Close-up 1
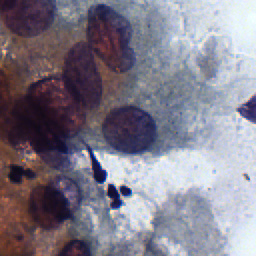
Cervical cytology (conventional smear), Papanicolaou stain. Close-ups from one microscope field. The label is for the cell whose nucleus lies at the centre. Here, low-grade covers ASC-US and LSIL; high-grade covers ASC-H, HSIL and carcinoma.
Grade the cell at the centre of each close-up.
Seen here: high-grade squamous abnormality (ASC-H, HSIL or carcinoma).
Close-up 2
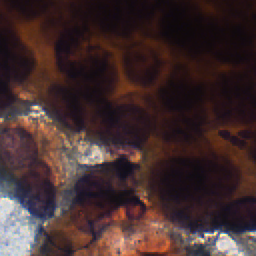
Classified as high-grade squamous abnormality (ASC-H, HSIL or carcinoma).
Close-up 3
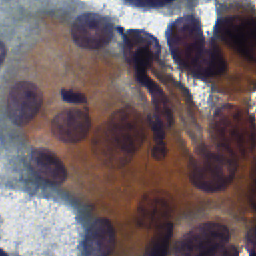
Read as low-grade (ASC-US or LSIL).
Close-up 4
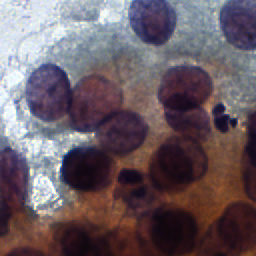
High-grade squamous abnormality (ASC-H, HSIL or carcinoma).